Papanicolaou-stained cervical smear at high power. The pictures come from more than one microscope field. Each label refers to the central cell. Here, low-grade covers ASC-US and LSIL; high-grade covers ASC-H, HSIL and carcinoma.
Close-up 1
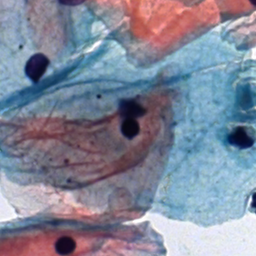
{"grade": "NILM"}
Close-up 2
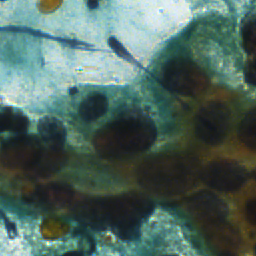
{"grade": "high-grade"}
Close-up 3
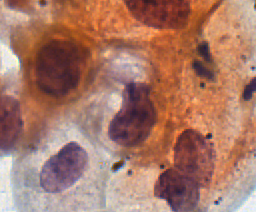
{"grade": "low-grade"}